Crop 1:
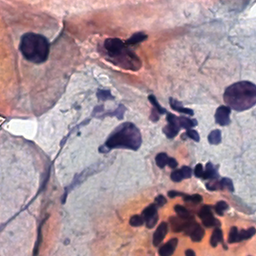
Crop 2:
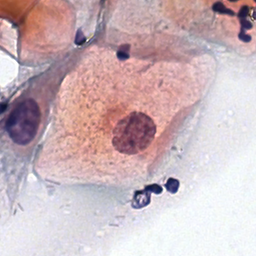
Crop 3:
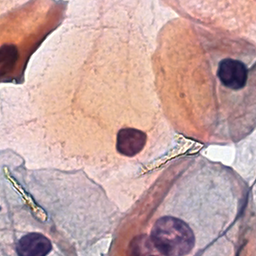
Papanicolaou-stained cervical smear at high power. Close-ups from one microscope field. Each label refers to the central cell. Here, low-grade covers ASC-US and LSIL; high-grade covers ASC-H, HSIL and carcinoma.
Crop 1: negative (NILM)
Crop 2: negative (NILM)
Crop 3: negative (NILM)